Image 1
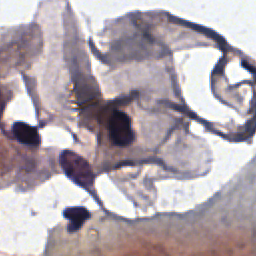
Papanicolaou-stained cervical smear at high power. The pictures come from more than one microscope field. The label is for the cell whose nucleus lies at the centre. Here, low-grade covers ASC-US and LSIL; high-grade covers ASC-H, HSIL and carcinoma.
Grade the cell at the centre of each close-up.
Interpretation: negative (NILM).
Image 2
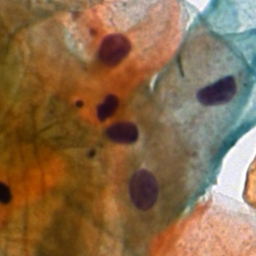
Classified as negative (NILM).
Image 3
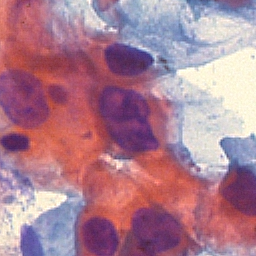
Seen here: low-grade range, ASC-US to LSIL.
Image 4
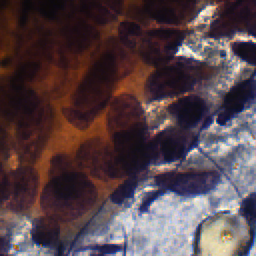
High-grade range, ASC-H to squamous cell carcinoma.
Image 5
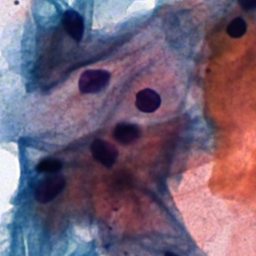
Classified as negative (NILM).